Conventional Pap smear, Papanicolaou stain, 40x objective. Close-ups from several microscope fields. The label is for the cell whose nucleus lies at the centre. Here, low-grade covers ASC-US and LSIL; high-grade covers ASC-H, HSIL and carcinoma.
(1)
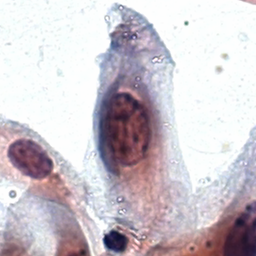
Grade: atypical or low-grade squamous change (ASC-US or LSIL)
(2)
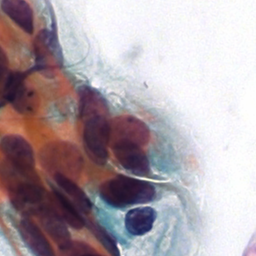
Grade: high-grade squamous abnormality (ASC-H, HSIL or carcinoma)
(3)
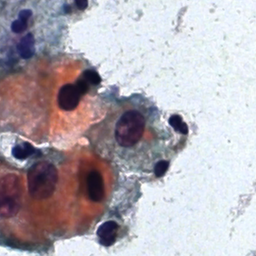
Grade: negative for intraepithelial lesion or malignancy (NILM)
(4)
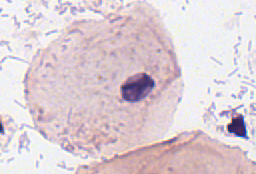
Grade: negative for intraepithelial lesion or malignancy (NILM)
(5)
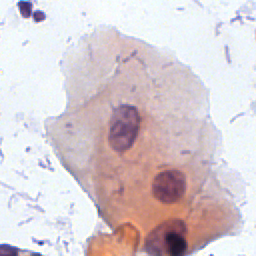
Grade: negative for intraepithelial lesion or malignancy (NILM)